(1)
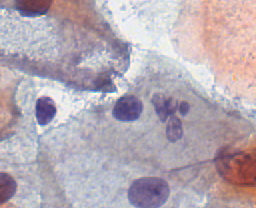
Conventional Pap smear, Papanicolaou stain, 40x objective.
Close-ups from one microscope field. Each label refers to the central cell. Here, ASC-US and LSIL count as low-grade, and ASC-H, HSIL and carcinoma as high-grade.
Interpretation: negative for intraepithelial lesion or malignancy (NILM).
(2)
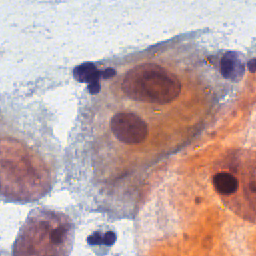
Interpretation: negative for intraepithelial lesion or malignancy (NILM).
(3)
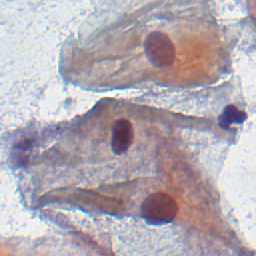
Seen here: negative for intraepithelial lesion or malignancy (NILM).
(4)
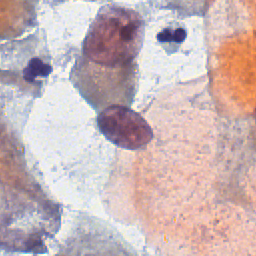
Classified as low-grade.